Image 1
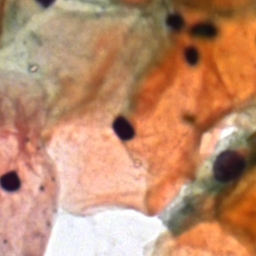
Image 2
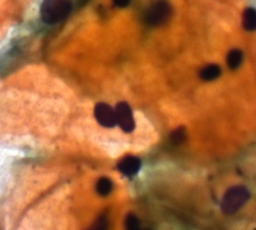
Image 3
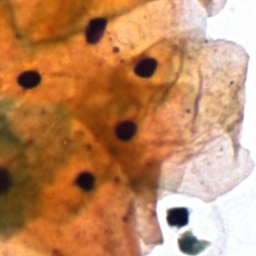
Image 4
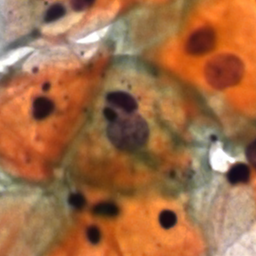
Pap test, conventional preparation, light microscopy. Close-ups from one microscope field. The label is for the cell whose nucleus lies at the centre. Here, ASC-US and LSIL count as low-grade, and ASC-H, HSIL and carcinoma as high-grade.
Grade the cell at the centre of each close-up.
Image 1: negative for intraepithelial lesion or malignancy (NILM)
Image 2: negative for intraepithelial lesion or malignancy (NILM)
Image 3: negative for intraepithelial lesion or malignancy (NILM)
Image 4: negative for intraepithelial lesion or malignancy (NILM)